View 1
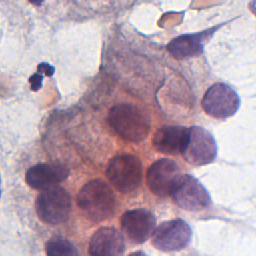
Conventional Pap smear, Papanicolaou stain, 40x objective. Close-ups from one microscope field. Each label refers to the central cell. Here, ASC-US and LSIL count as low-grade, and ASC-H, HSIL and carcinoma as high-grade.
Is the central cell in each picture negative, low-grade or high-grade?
Negative (NILM).
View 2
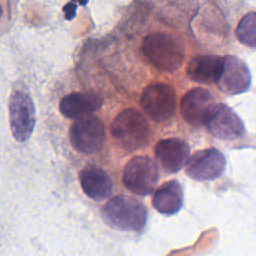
Seen here: negative (NILM).
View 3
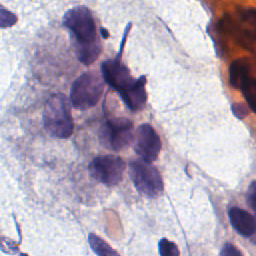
Seen here: negative (NILM).
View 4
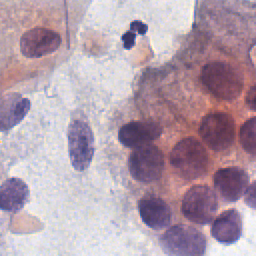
Read as negative (NILM).